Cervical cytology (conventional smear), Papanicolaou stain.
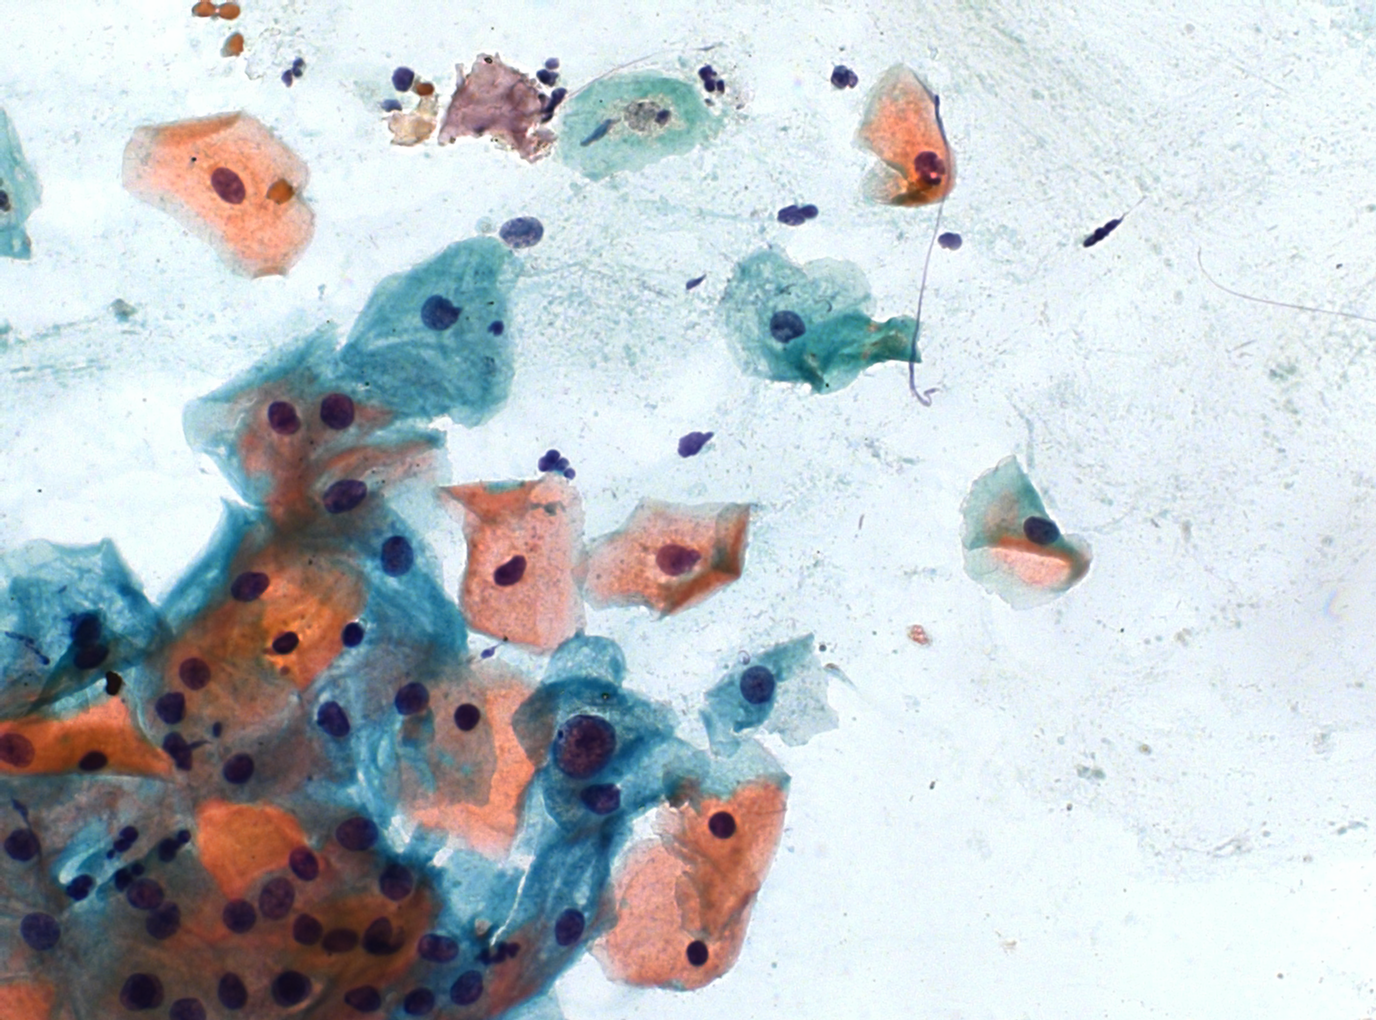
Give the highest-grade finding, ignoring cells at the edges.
Low-grade (ASC-US or LSIL).
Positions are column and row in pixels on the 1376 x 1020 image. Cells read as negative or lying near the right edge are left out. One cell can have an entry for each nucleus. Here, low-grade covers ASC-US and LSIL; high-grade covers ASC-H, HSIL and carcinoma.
- column 585, row 745: low-grade (ASC-US or LSIL)